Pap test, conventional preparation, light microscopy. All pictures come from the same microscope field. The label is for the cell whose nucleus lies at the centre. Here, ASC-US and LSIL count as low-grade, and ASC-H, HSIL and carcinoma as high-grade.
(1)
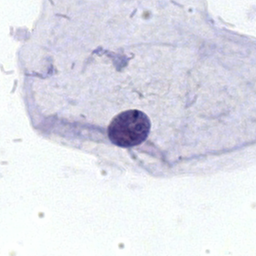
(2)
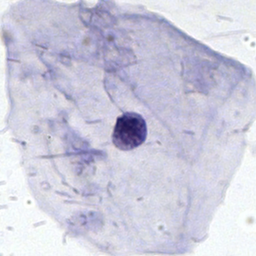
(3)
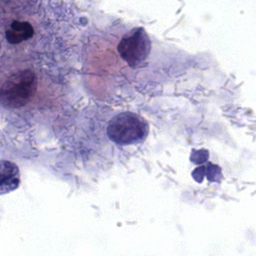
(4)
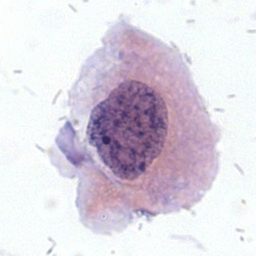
Image 1: negative for intraepithelial lesion or malignancy (NILM)
Image 2: negative for intraepithelial lesion or malignancy (NILM)
Image 3: negative for intraepithelial lesion or malignancy (NILM)
Image 4: low-grade (ASC-US or LSIL)